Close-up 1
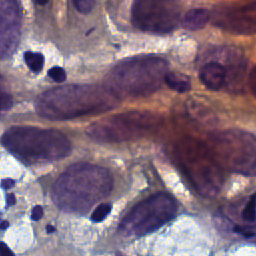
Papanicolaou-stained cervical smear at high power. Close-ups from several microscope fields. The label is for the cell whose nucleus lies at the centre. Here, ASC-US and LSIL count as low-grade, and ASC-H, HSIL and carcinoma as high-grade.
Interpretation: high-grade.
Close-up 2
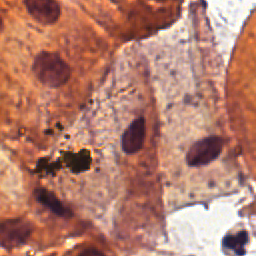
Interpretation: negative for intraepithelial lesion or malignancy (NILM).
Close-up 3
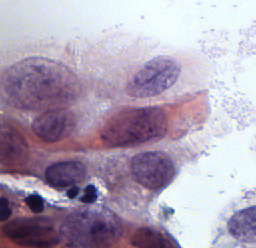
Read as high-grade.
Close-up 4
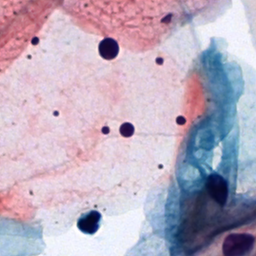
Seen here: negative for intraepithelial lesion or malignancy (NILM).
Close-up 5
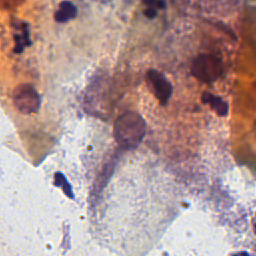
Classified as negative for intraepithelial lesion or malignancy (NILM).
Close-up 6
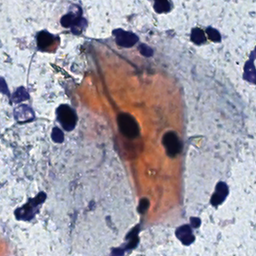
Classified as negative for intraepithelial lesion or malignancy (NILM).
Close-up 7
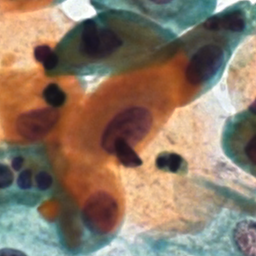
Low-grade.
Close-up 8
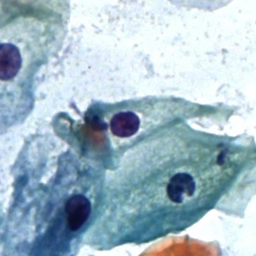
Interpretation: negative for intraepithelial lesion or malignancy (NILM).